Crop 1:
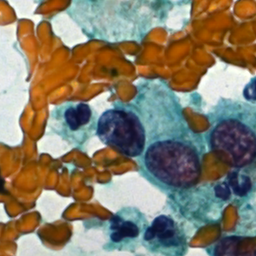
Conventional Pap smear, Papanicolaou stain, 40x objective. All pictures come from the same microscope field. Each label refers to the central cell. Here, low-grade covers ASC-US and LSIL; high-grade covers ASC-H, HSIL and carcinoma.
Read as high-grade squamous abnormality (ASC-H, HSIL or carcinoma).
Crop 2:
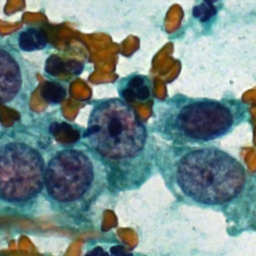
Classified as high-grade squamous abnormality (ASC-H, HSIL or carcinoma).
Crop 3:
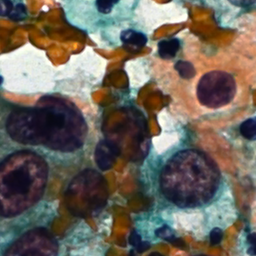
Classified as high-grade squamous abnormality (ASC-H, HSIL or carcinoma).
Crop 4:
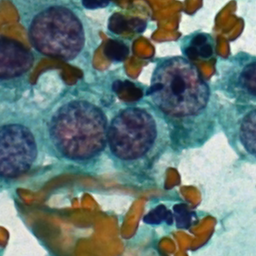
Interpretation: high-grade squamous abnormality (ASC-H, HSIL or carcinoma).
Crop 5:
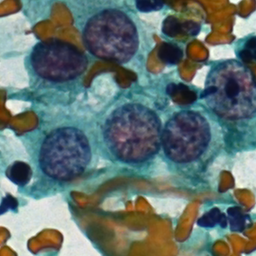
Read as high-grade squamous abnormality (ASC-H, HSIL or carcinoma).